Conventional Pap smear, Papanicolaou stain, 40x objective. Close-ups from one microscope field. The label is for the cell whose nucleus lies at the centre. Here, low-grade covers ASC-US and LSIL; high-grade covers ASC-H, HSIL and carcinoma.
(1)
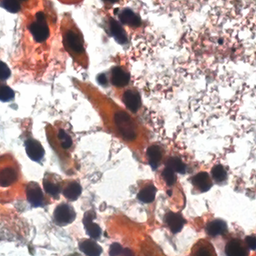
High-grade range, ASC-H to squamous cell carcinoma.
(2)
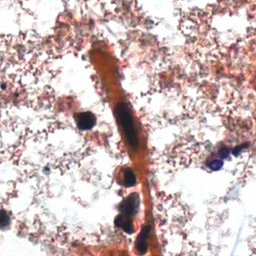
Classified as high-grade range, ASC-H to squamous cell carcinoma.
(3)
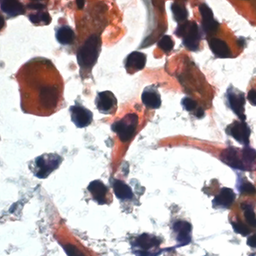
Seen here: high-grade range, ASC-H to squamous cell carcinoma.
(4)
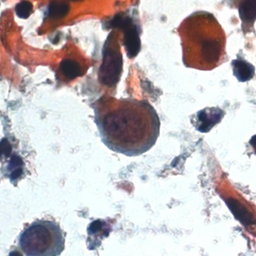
Read as negative (NILM).